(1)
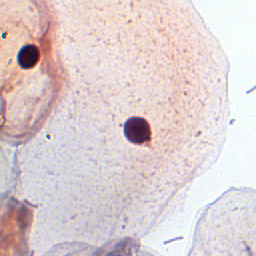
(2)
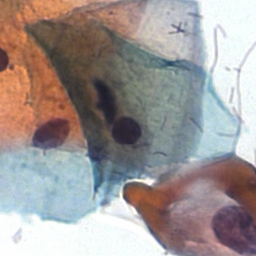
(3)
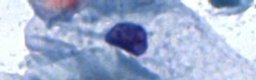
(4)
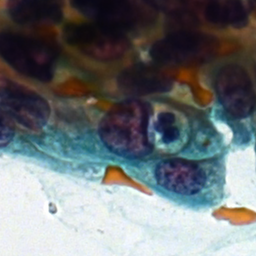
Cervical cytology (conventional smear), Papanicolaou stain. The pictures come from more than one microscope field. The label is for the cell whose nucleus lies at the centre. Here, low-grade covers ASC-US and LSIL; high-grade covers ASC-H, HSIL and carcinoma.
Image 1: NILM
Image 2: NILM
Image 3: NILM
Image 4: high-grade (ASC-H or worse)